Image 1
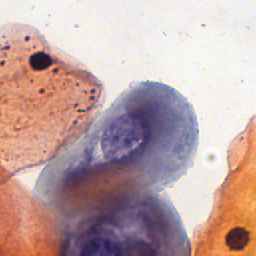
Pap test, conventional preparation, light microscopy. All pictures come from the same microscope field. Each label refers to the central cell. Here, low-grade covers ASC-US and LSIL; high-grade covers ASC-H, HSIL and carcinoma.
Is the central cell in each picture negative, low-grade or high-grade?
Interpretation: low-grade (ASC-US or LSIL).
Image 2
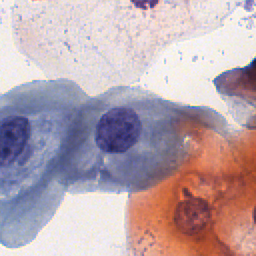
Seen here: low-grade (ASC-US or LSIL).
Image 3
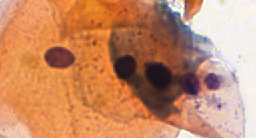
Classified as negative (NILM).
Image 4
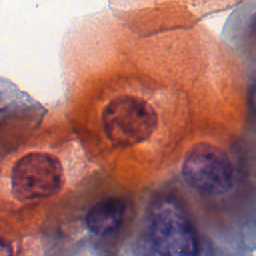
Low-grade (ASC-US or LSIL).
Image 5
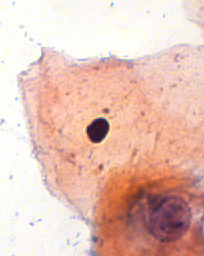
Negative (NILM).
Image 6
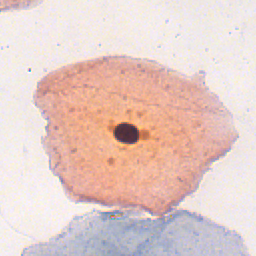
Read as negative (NILM).
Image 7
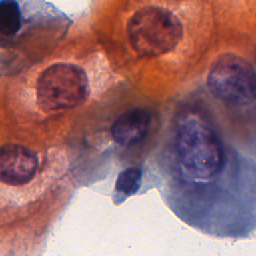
Read as low-grade (ASC-US or LSIL).
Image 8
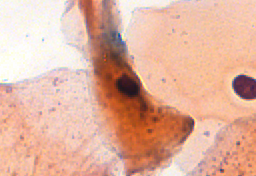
Negative (NILM).